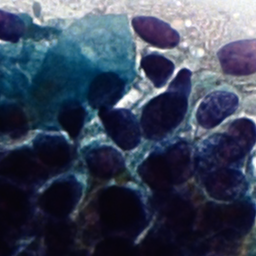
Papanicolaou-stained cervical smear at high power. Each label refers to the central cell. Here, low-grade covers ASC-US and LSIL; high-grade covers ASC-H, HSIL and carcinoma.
High-grade.